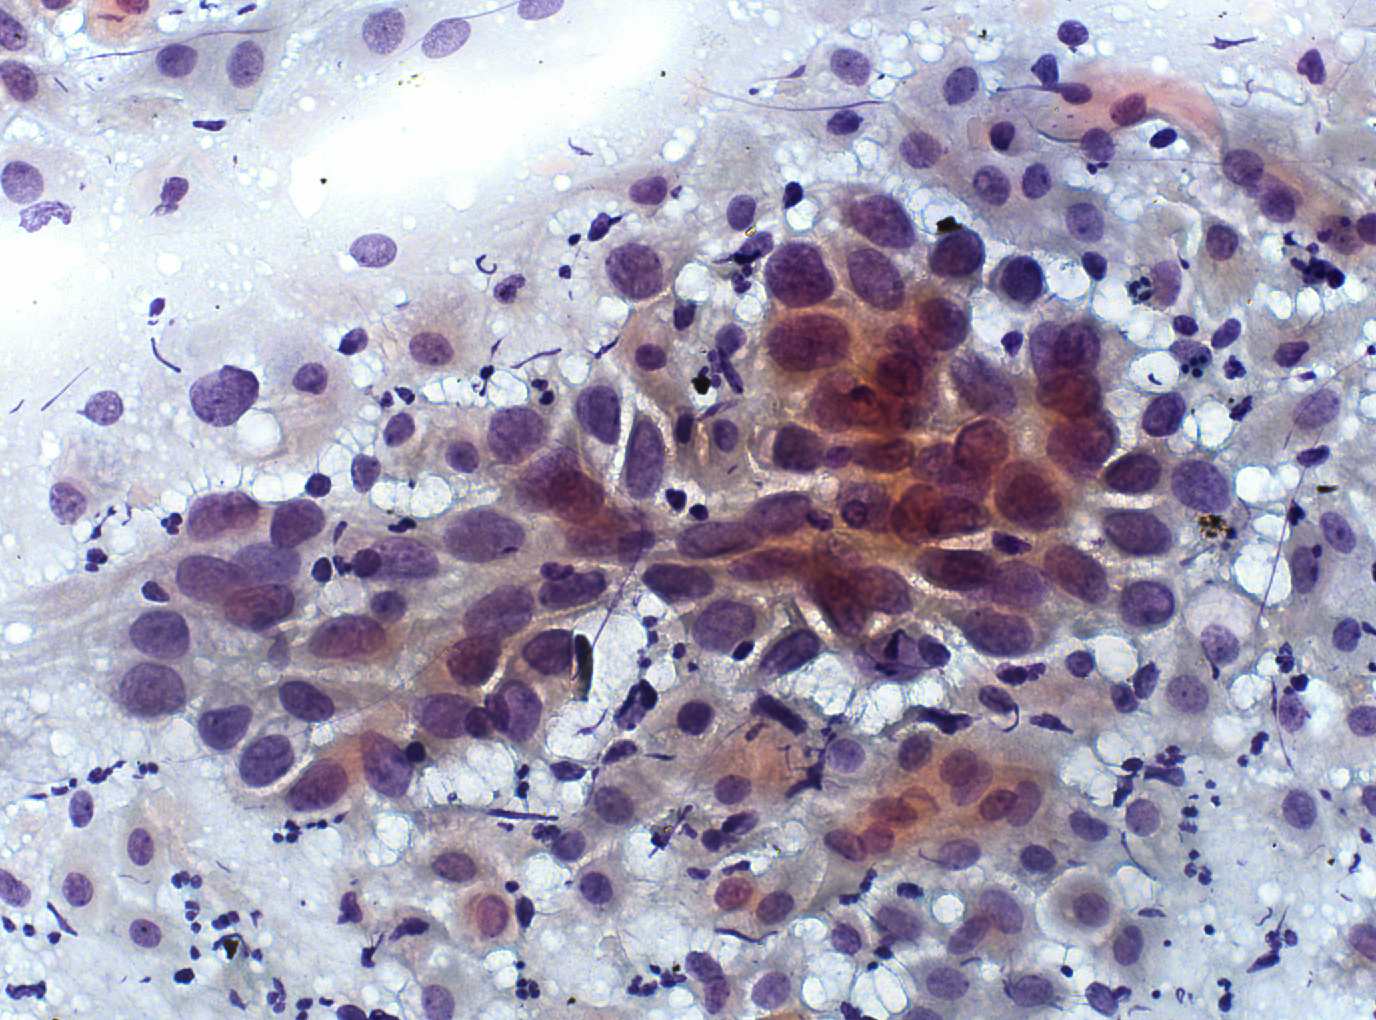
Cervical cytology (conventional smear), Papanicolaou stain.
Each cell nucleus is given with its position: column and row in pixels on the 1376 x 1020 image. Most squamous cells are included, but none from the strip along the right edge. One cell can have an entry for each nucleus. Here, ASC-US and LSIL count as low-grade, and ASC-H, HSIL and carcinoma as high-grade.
High-grade (ASC-H or worse): column 887, row 217; column 955, row 255; column 642, row 262; column 800, row 267; column 883, row 272; column 1028, row 280; column 939, row 322; column 810, row 334; column 1078, row 345; column 913, row 346; column 1045, row 355; column 905, row 362; column 979, row 381; column 224, row 392; column 1078, row 392; column 864, row 405; column 827, row 409; column 1163, row 411; column 603, row 414; column 517, row 424; column 797, row 444; column 974, row 444; column 1100, row 445; column 1072, row 446; column 643, row 457; column 1135, row 469; column 550, row 477; column 1205, row 487; column 574, row 492; column 1025, row 495; column 870, row 506; column 955, row 510; column 784, row 511; column 908, row 512; column 213, row 516; column 283, row 519; column 482, row 528; column 617, row 530; column 712, row 532; column 1139, row 532; column 402, row 557; column 269, row 559; column 215, row 562; column 770, row 566; column 960, row 566; column 1092, row 575; column 1012, row 581; column 685, row 584; column 878, row 584; column 575, row 587; column 259, row 595; column 839, row 601; column 1157, row 604; column 502, row 614; column 725, row 622; column 158, row 627; column 995, row 629; column 353, row 630; column 479, row 636; column 790, row 647; column 548, row 652; column 895, row 656; column 144, row 686; column 323, row 689; column 463, row 712; column 504, row 712; column 220, row 725; column 279, row 759; column 385, row 762; column 312, row 785
NILM: column 455, row 34; column 387, row 35; column 1078, row 39; column 179, row 62; column 857, row 64; column 250, row 65; column 1053, row 70; column 972, row 85; column 1082, row 99; column 1128, row 110; column 848, row 118; column 1097, row 148; column 925, row 149; column 1247, row 169; column 1035, row 179; column 1004, row 180; column 654, row 184; column 19, row 189; column 742, row 210; column 1088, row 220; column 1218, row 247; column 370, row 255; column 1163, row 288; column 433, row 347; column 309, row 375; column 405, row 426; column 360, row 472; column 68, row 502; column 1227, row 645; column 1179, row 690; column 998, row 694; column 697, row 722; column 917, row 749; column 839, row 754; column 955, row 762; column 975, row 779; column 739, row 790; column 610, row 805; column 887, row 808; column 82, row 810; column 1023, row 812; column 1144, row 820; column 1089, row 822; column 567, row 834; column 848, row 842; column 874, row 843; column 145, row 849; column 955, row 853; column 463, row 865; column 735, row 889; column 597, row 890; column 75, row 893; column 1004, row 899; column 1094, row 904; column 492, row 905; column 783, row 909; column 899, row 917; column 972, row 930; column 150, row 935; column 1128, row 938; column 845, row 942; column 705, row 963; column 779, row 987; column 953, row 990; column 1043, row 992; column 430, row 1015
Listed nuclei by grade: 70 high-grade and 66 NILM.
Most severe finding listed: high-grade (ASC-H or worse).